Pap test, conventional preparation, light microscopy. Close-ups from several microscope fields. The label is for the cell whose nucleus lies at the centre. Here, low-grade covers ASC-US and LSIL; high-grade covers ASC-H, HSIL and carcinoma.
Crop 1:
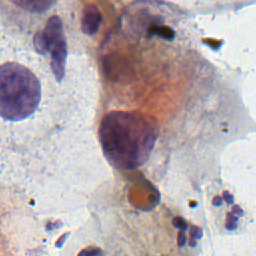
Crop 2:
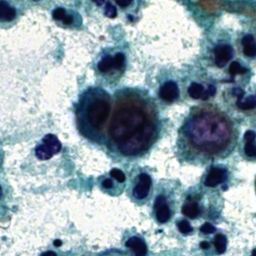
Crop 1: low-grade range, ASC-US to LSIL
Crop 2: high-grade (ASC-H or worse)